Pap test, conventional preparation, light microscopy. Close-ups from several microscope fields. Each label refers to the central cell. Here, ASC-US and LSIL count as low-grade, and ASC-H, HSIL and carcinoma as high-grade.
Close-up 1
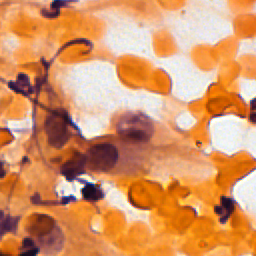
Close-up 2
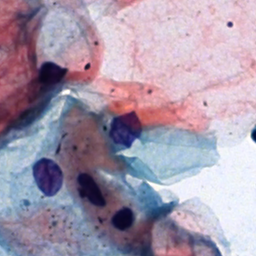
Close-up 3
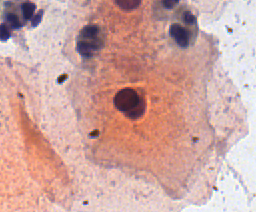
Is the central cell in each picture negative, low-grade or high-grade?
Close-up 1: negative (NILM)
Close-up 2: negative (NILM)
Close-up 3: negative (NILM)